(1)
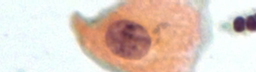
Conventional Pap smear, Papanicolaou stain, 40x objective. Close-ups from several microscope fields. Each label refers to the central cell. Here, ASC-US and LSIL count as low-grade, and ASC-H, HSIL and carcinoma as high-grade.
NILM.
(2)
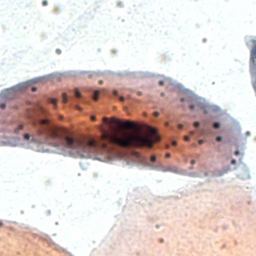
Classified as low-grade range, ASC-US to LSIL.
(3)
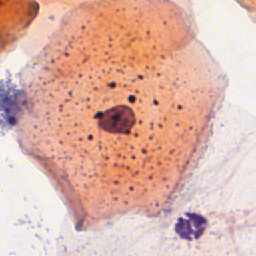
Interpretation: NILM.
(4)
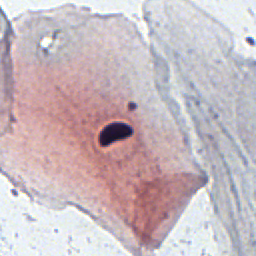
Read as NILM.
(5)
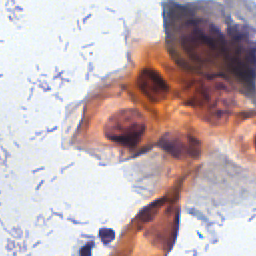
Low-grade range, ASC-US to LSIL.
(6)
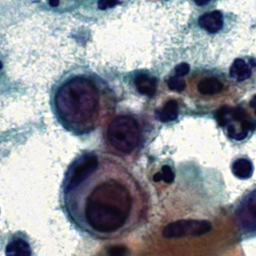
Seen here: high-grade.